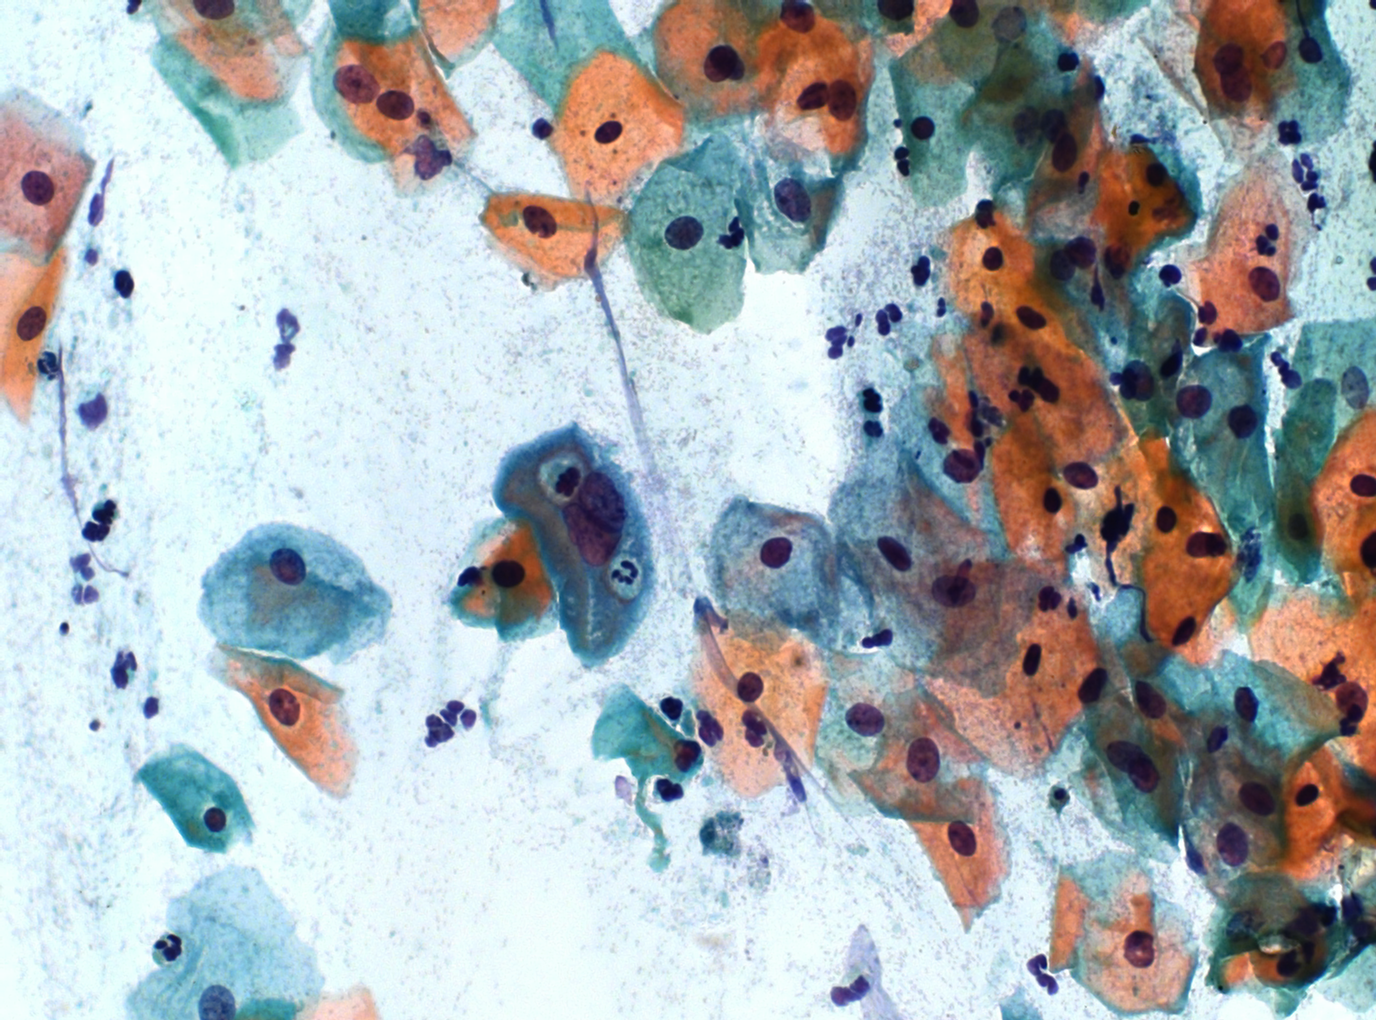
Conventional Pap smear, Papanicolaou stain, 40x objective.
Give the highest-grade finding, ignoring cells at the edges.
Low-grade (ASC-US or LSIL).
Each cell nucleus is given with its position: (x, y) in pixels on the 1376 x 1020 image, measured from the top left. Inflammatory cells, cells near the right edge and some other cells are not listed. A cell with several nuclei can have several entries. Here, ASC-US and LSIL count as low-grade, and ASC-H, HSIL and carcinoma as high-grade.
- (965, 12): NILM
- (798, 14): NILM
- (1228, 57): NILM
- (722, 66): NILM
- (1241, 83): NILM
- (352, 84): NILM
- (814, 98): NILM
- (842, 100): NILM
- (400, 106): NILM
- (1052, 119): NILM
- (920, 132): NILM
- (602, 134): NILM
- (1063, 155): NILM
- (1152, 172): NILM
- (38, 186): NILM
- (791, 206): NILM
- (538, 222): NILM
- (682, 234): NILM
- (1076, 252): NILM
- (995, 258): NILM
- (1116, 258): NILM
- (1054, 276): NILM
- (1266, 282): NILM
- (1034, 319): NILM
- (31, 322): NILM
- (1140, 380): NILM
- (1192, 406): NILM
- (1247, 420): NILM
- (935, 429): NILM
- (1078, 478): NILM
- (604, 498): low-grade
- (1051, 499): NILM
- (1164, 521): NILM
- (593, 534): low-grade
- (891, 551): NILM
- (776, 554): NILM
- (291, 566): NILM
- (507, 573): NILM
- (948, 591): NILM
- (1184, 631): NILM
- (1030, 663): NILM
- (1091, 689): NILM
- (752, 690): NILM
- (1251, 701): NILM
- (286, 704): NILM
- (1151, 706): NILM
- (866, 718): NILM
- (1127, 753): NILM
- (924, 759): NILM
- (1145, 774): NILM
- (1262, 799): NILM
- (216, 822): NILM
- (964, 842): NILM
- (1233, 843): NILM
- (1143, 948): NILM
- (218, 1007): NILM
Listed nuclei by grade: 54 NILM and 2 low-grade.